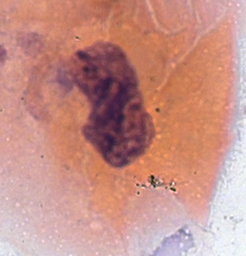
Conventional Pap smear, Papanicolaou stain, 40x objective.
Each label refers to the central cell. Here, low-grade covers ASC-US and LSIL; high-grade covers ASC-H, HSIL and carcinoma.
Grade: low-grade (ASC-US or LSIL)